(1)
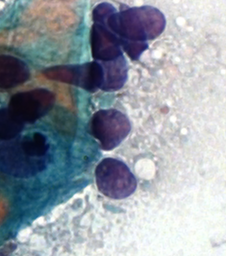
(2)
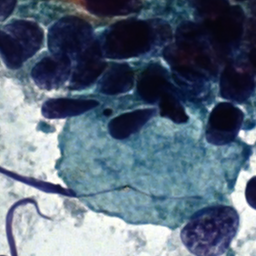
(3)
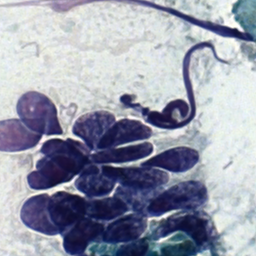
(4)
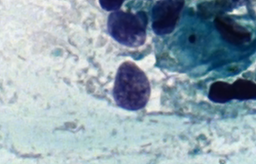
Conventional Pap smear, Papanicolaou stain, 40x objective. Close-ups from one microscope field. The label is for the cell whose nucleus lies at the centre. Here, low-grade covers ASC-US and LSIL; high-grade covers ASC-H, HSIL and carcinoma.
Image 1: high-grade
Image 2: high-grade
Image 3: high-grade
Image 4: high-grade